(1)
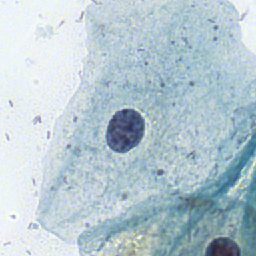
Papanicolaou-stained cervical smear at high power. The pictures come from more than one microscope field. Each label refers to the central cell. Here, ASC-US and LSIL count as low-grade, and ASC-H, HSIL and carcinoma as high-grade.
Grade: negative (NILM)
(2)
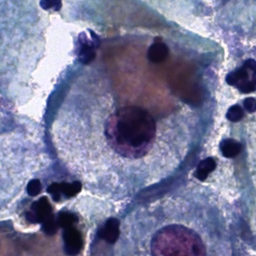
Grade: low-grade range, ASC-US to LSIL
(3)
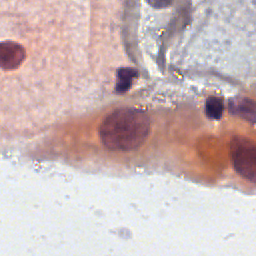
Grade: low-grade range, ASC-US to LSIL
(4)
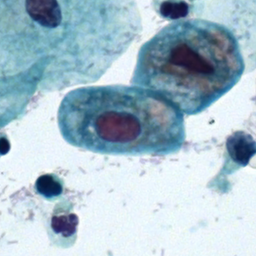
Grade: negative (NILM)
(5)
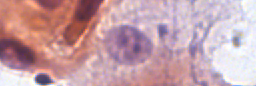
Grade: low-grade range, ASC-US to LSIL
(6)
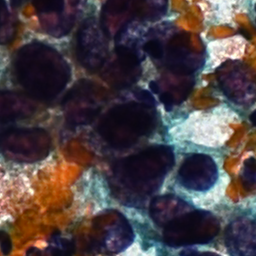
Grade: high-grade range, ASC-H to squamous cell carcinoma
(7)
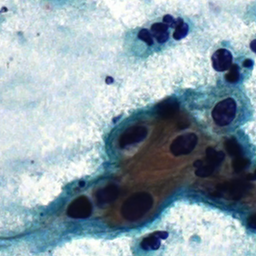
Grade: low-grade range, ASC-US to LSIL
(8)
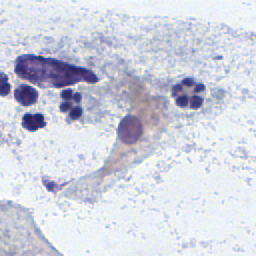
Grade: negative (NILM)